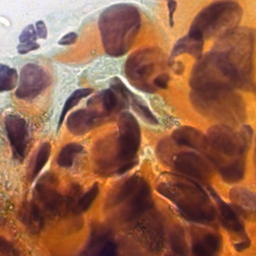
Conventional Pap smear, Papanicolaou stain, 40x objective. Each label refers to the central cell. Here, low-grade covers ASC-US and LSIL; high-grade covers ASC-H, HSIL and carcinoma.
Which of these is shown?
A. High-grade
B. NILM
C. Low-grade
A. High-grade